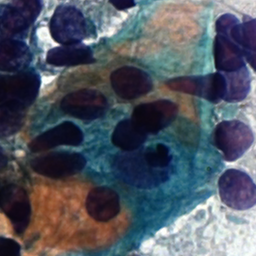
Pap test, conventional preparation, light microscopy.
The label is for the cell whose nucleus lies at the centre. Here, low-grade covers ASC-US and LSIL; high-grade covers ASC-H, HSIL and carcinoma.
Read as high-grade squamous abnormality (ASC-H, HSIL or carcinoma).